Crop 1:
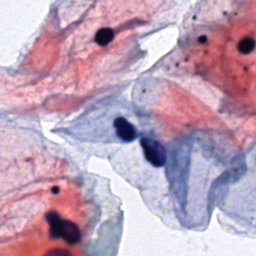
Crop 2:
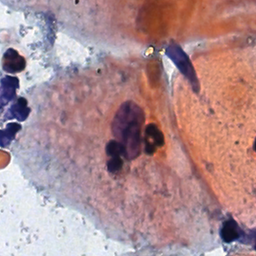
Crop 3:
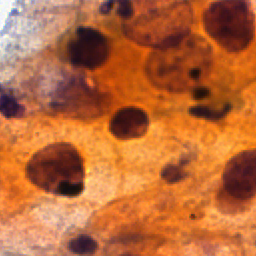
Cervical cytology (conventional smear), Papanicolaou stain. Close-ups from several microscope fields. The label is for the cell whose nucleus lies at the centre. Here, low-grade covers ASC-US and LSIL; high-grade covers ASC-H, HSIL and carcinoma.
Crop 1: NILM
Crop 2: low-grade range, ASC-US to LSIL
Crop 3: low-grade range, ASC-US to LSIL